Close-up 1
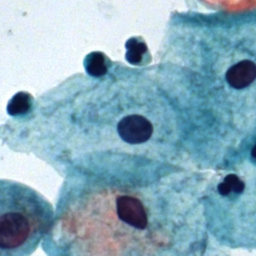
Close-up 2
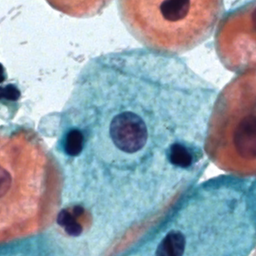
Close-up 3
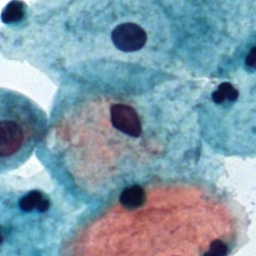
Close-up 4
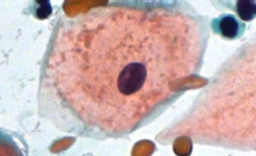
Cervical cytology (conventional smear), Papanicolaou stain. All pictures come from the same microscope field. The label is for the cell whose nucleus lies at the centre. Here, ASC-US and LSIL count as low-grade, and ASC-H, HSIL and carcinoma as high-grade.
Close-up 1: NILM
Close-up 2: NILM
Close-up 3: NILM
Close-up 4: NILM